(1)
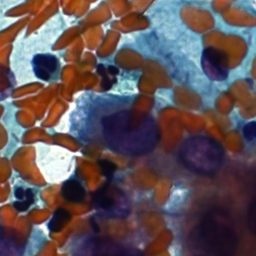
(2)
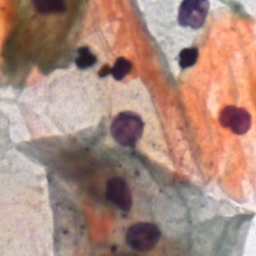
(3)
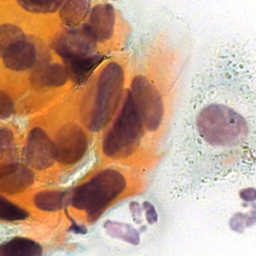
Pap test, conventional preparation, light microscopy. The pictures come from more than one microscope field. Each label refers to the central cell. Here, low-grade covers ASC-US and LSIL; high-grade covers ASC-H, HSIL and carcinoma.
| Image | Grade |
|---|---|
| 1 | high-grade |
| 2 | NILM |
| 3 | high-grade |